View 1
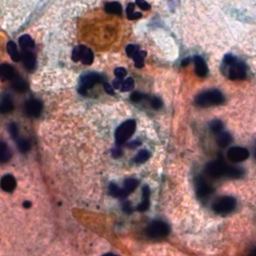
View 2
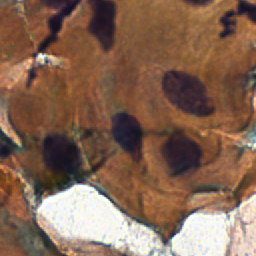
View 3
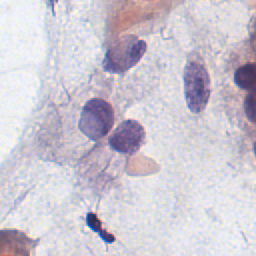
Papanicolaou-stained cervical smear at high power.
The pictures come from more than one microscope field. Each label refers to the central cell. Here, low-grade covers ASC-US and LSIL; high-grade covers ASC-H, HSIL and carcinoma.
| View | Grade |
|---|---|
| 1 | negative for intraepithelial lesion or malignancy (NILM) |
| 2 | atypical or low-grade squamous change (ASC-US or LSIL) |
| 3 | negative for intraepithelial lesion or malignancy (NILM) |